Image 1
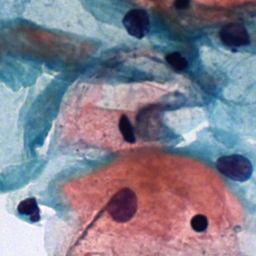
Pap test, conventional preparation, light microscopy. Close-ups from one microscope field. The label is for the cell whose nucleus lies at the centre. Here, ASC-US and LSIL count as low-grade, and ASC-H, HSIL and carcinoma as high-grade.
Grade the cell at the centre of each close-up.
Negative (NILM).
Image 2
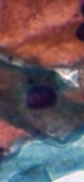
Read as negative (NILM).
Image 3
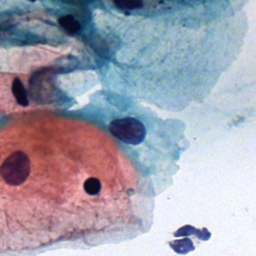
Seen here: negative (NILM).
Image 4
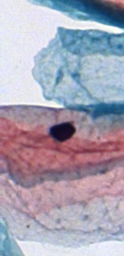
Negative (NILM).
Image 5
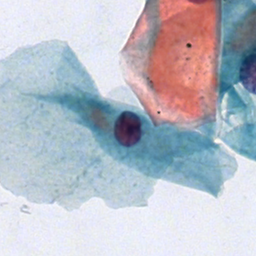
Negative (NILM).